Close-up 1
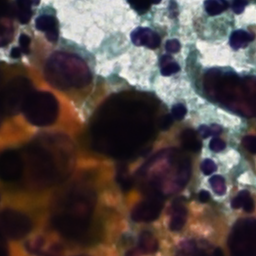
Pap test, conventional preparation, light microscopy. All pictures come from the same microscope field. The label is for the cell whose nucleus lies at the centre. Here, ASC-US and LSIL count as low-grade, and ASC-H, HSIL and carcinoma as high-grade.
Seen here: high-grade.
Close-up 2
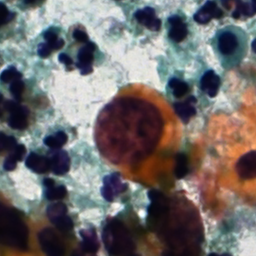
Read as high-grade.
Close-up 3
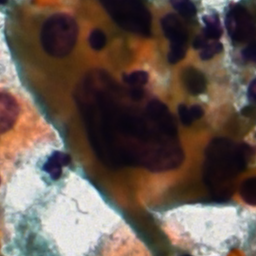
High-grade.
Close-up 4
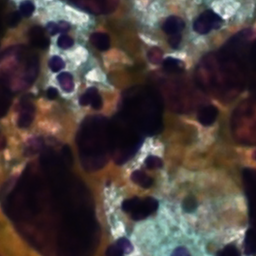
High-grade.
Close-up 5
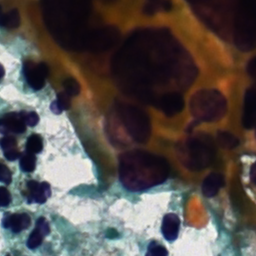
Seen here: high-grade.